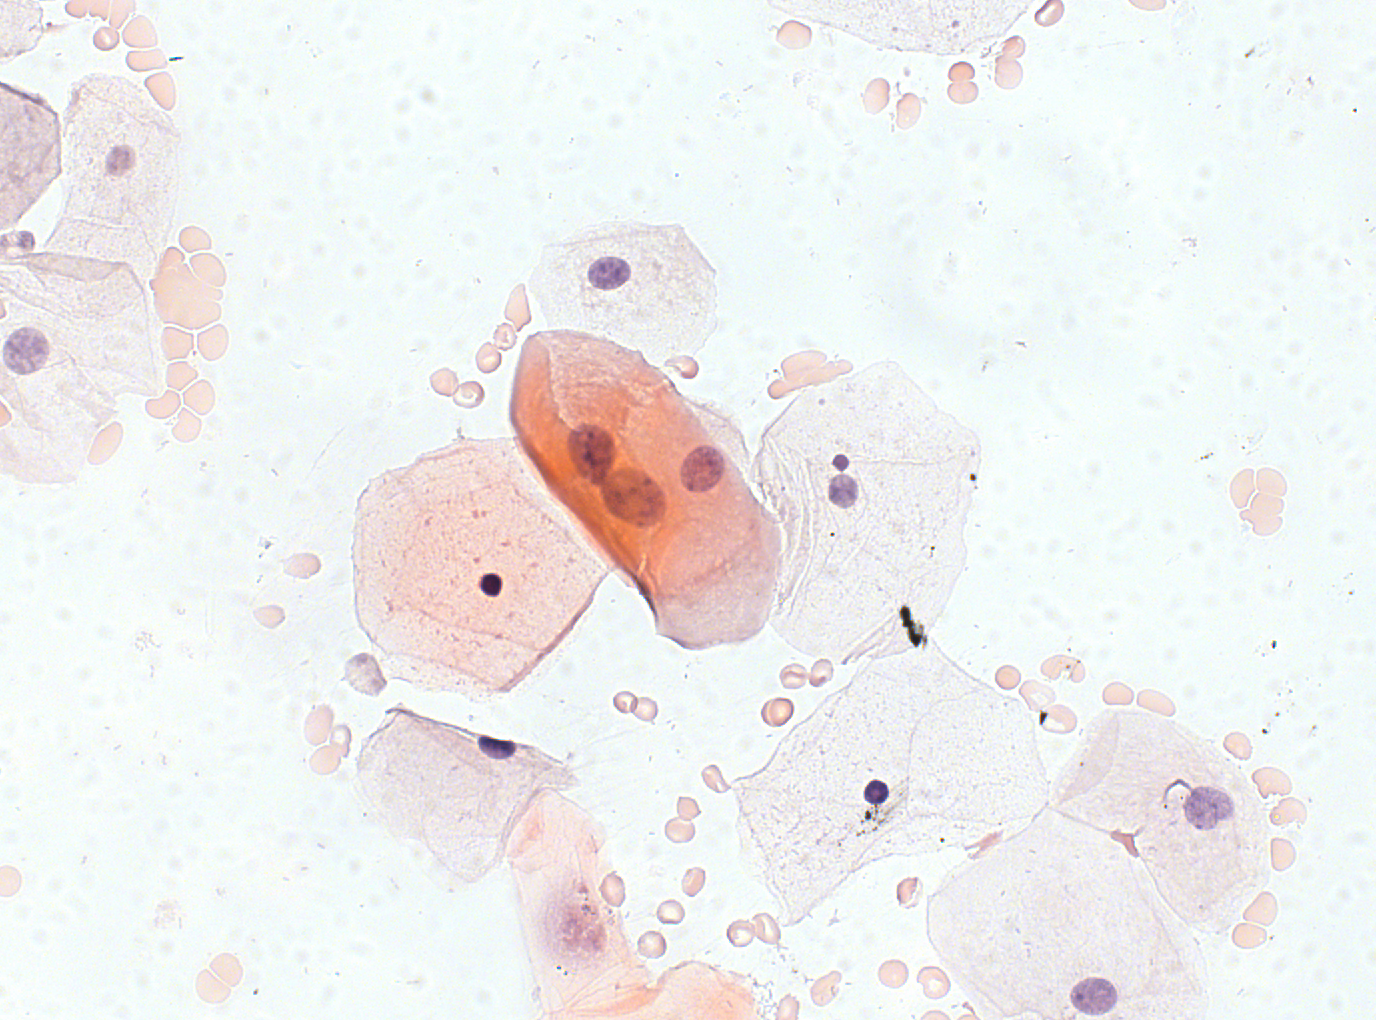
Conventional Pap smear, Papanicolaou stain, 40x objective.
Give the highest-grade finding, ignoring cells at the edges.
Low-grade (ASC-US or LSIL).
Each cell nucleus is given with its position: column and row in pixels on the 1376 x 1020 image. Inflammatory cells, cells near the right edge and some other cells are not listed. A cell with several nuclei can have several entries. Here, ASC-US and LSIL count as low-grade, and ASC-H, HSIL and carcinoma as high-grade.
Low-grade (ASC-US or LSIL): column 588, row 454; column 707, row 469; column 623, row 491
NILM: column 122, row 163; column 615, row 278; column 28, row 348; column 842, row 494; column 492, row 580; column 489, row 748; column 872, row 793; column 1209, row 809; column 1088, row 995